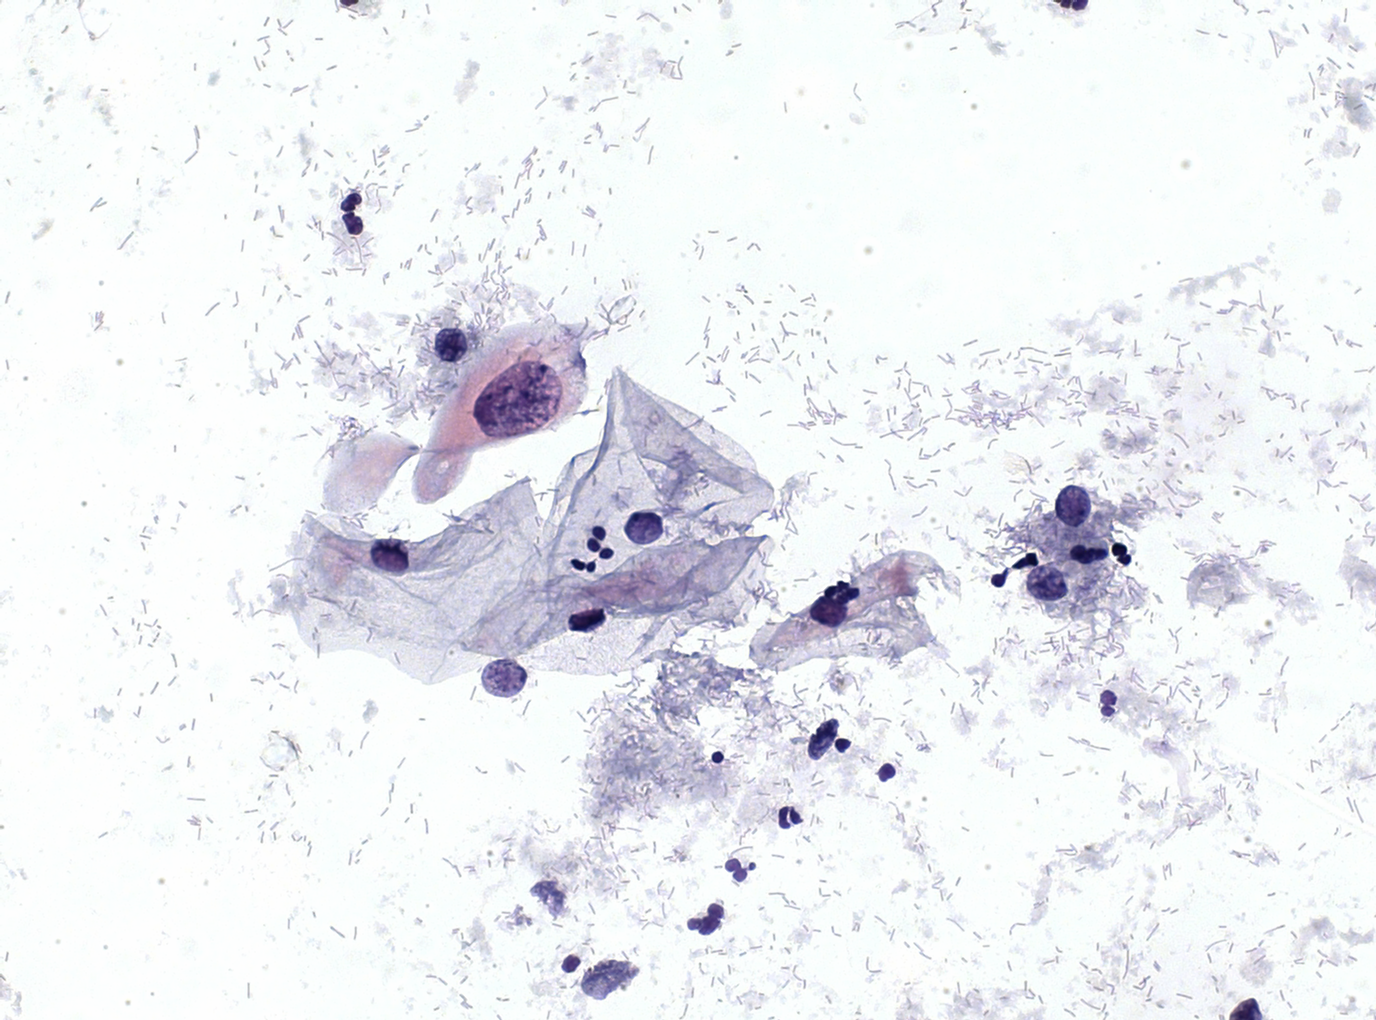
Pap test, conventional preparation, light microscopy.
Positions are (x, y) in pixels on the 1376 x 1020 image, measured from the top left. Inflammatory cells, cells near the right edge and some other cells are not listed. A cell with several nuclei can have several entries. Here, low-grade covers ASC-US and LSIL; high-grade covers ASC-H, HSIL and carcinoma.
Low-grade (ASC-US or LSIL): (518, 402)
Negative for intraepithelial lesion or malignancy (NILM): (1073, 503); (643, 525); (388, 550); (1045, 581); (833, 607); (590, 620)
Listed nuclei by grade: 6 NILM and 1 low-grade.
Most severe finding listed: low-grade (ASC-US or LSIL).